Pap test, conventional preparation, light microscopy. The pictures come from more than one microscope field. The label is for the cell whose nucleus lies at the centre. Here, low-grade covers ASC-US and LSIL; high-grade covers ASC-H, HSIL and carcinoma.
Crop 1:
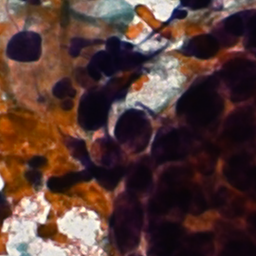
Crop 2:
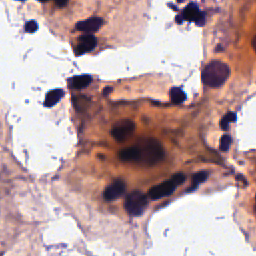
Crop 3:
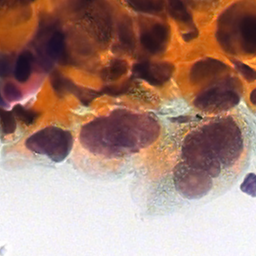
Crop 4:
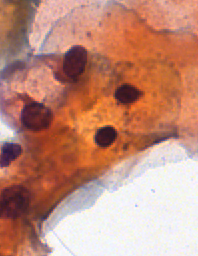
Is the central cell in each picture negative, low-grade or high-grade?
Crop 1: high-grade range, ASC-H to squamous cell carcinoma
Crop 2: NILM
Crop 3: high-grade range, ASC-H to squamous cell carcinoma
Crop 4: NILM